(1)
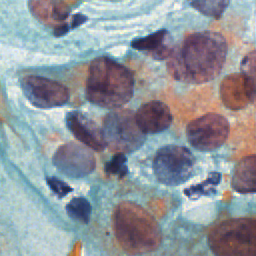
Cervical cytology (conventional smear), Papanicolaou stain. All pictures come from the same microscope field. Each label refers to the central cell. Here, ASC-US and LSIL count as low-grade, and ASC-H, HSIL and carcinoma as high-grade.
Seen here: high-grade (ASC-H or worse).
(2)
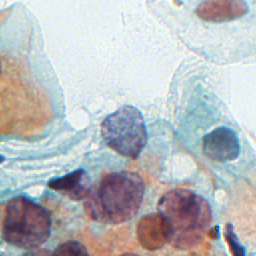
Read as high-grade (ASC-H or worse).
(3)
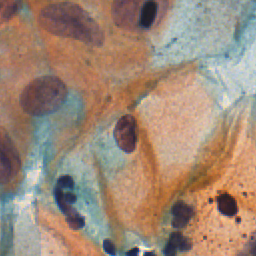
Negative (NILM).
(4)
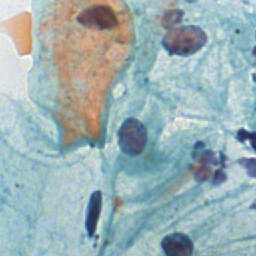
Negative (NILM).
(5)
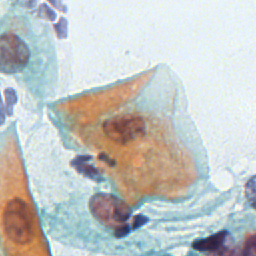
Interpretation: negative (NILM).
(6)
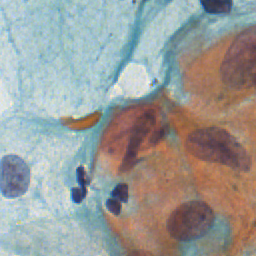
Interpretation: low-grade range, ASC-US to LSIL.
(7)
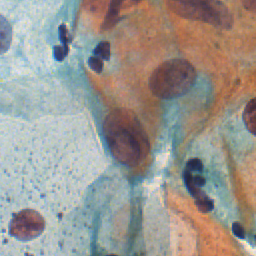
Interpretation: low-grade range, ASC-US to LSIL.
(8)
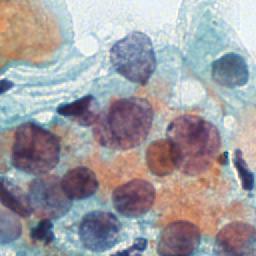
Classified as high-grade (ASC-H or worse).